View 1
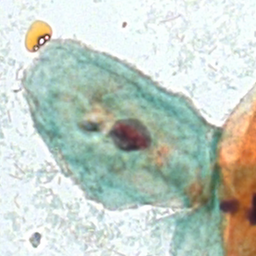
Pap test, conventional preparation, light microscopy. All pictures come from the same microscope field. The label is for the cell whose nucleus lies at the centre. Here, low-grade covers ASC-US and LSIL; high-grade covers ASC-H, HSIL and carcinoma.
Negative (NILM).
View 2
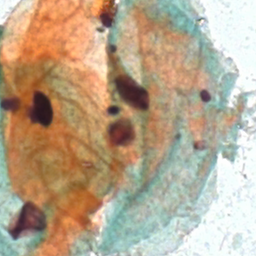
Classified as negative (NILM).
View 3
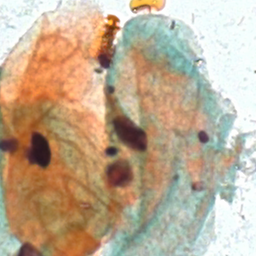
Classified as negative (NILM).
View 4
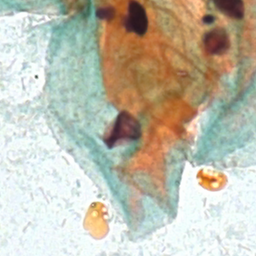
Read as negative (NILM).